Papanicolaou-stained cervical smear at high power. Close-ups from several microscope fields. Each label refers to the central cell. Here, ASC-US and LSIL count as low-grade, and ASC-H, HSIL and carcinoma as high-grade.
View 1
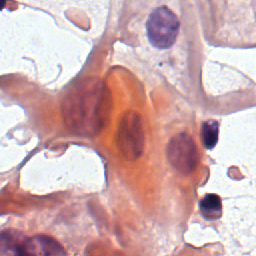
Seen here: low-grade range, ASC-US to LSIL.
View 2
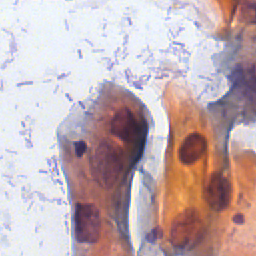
Interpretation: low-grade range, ASC-US to LSIL.
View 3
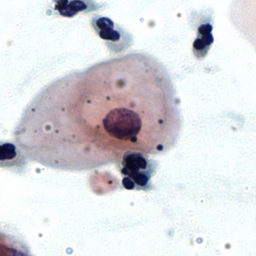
Interpretation: negative for intraepithelial lesion or malignancy (NILM).
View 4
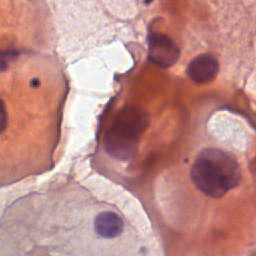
Interpretation: low-grade range, ASC-US to LSIL.